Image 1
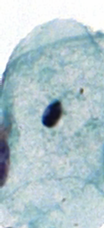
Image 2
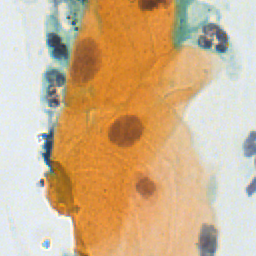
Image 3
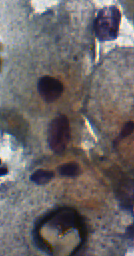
Conventional Pap smear, Papanicolaou stain, 40x objective.
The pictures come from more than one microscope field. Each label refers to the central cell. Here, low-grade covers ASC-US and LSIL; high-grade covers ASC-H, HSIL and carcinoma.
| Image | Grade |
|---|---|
| 1 | negative (NILM) |
| 2 | negative (NILM) |
| 3 | negative (NILM) |